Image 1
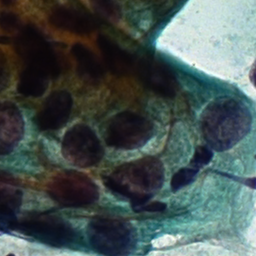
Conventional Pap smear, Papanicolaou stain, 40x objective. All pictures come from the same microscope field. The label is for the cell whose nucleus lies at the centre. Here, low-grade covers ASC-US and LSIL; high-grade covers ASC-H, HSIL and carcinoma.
High-grade.
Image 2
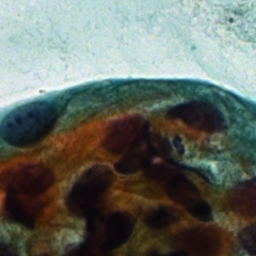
Classified as high-grade.
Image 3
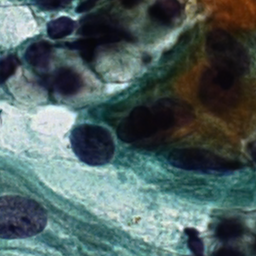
Classified as high-grade.
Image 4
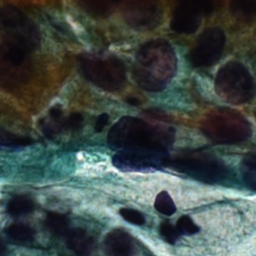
High-grade.
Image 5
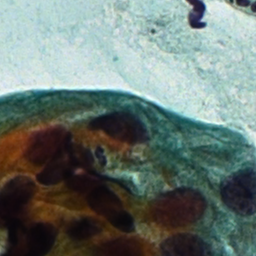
Interpretation: high-grade.